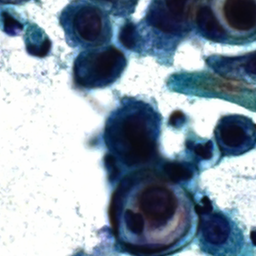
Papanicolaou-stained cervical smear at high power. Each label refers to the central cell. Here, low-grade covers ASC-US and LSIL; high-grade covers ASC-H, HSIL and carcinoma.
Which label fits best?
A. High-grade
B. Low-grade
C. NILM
A. High-grade